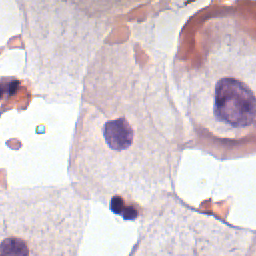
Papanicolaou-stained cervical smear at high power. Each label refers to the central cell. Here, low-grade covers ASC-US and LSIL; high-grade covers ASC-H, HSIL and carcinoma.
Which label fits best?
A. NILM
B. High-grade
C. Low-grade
A. NILM